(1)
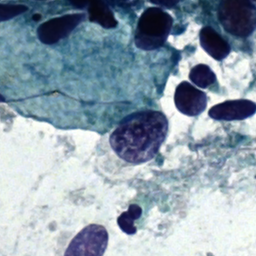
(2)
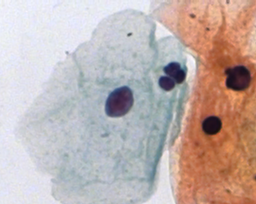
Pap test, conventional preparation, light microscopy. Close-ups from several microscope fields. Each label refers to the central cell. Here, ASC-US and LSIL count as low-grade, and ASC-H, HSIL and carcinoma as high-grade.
Image 1: high-grade range, ASC-H to squamous cell carcinoma
Image 2: negative for intraepithelial lesion or malignancy (NILM)